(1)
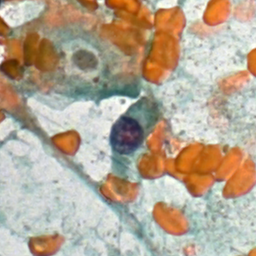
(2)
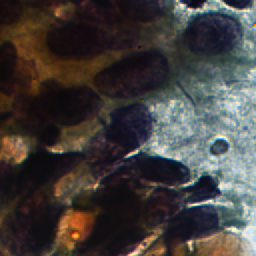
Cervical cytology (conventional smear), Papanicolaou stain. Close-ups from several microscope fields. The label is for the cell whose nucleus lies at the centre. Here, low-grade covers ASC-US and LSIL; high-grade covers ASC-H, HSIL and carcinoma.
Image 1: negative for intraepithelial lesion or malignancy (NILM)
Image 2: high-grade squamous abnormality (ASC-H, HSIL or carcinoma)